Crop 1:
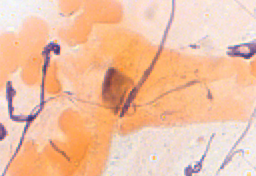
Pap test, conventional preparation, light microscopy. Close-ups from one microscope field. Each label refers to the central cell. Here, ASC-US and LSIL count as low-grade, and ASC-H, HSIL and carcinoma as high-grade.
Read as negative (NILM).
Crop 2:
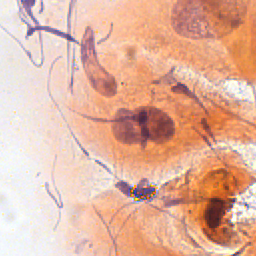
Interpretation: low-grade.
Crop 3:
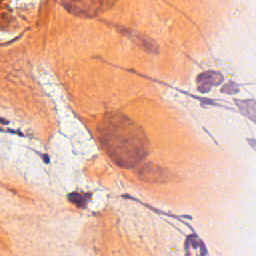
Classified as low-grade.
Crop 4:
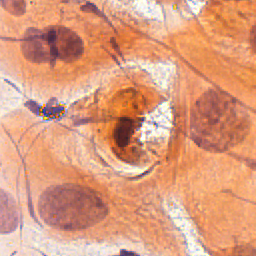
Negative (NILM).
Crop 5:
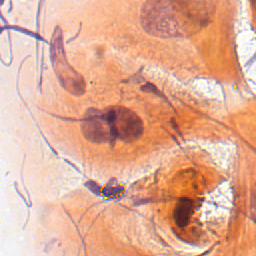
Low-grade.
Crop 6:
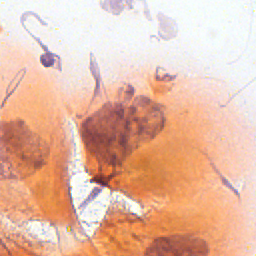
Interpretation: low-grade.